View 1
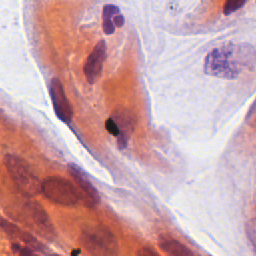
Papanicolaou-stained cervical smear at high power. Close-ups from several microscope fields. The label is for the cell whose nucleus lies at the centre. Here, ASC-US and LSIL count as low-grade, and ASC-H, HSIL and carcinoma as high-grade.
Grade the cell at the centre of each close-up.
Interpretation: low-grade.
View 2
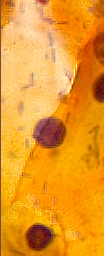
Seen here: NILM.
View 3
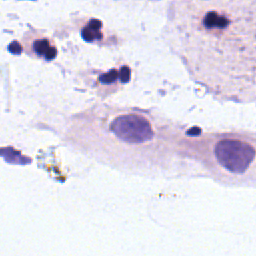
Interpretation: NILM.
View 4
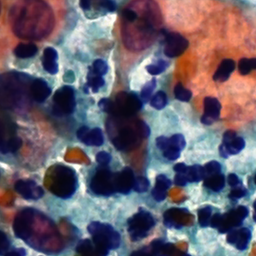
Read as high-grade range, ASC-H to squamous cell carcinoma.
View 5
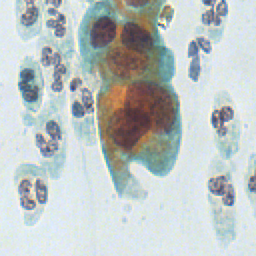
Interpretation: high-grade range, ASC-H to squamous cell carcinoma.
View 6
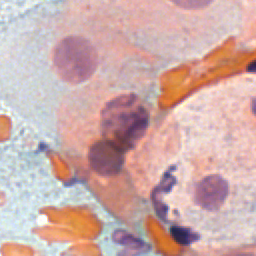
Seen here: NILM.
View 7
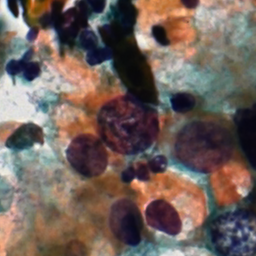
Classified as high-grade range, ASC-H to squamous cell carcinoma.
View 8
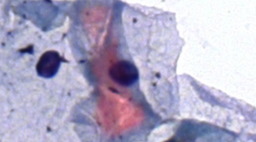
Classified as NILM.